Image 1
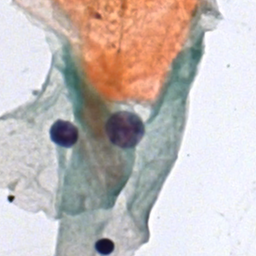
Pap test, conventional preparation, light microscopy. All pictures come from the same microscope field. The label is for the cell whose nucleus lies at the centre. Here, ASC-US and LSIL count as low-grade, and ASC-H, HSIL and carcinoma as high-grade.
Interpretation: NILM.
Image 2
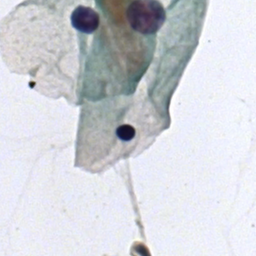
Seen here: NILM.
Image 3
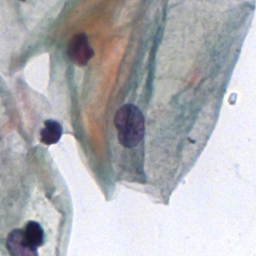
NILM.
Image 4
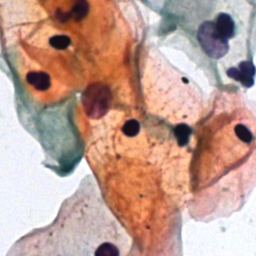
Seen here: NILM.